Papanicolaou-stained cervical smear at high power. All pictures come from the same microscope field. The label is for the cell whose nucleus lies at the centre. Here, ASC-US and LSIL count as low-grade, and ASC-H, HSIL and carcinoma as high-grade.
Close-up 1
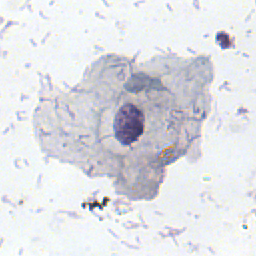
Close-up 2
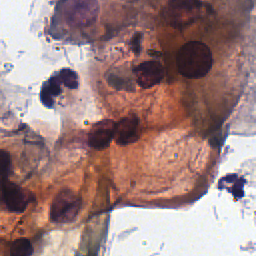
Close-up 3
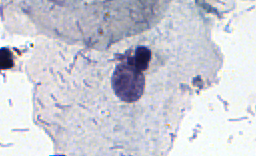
Close-up 1: NILM
Close-up 2: low-grade range, ASC-US to LSIL
Close-up 3: NILM